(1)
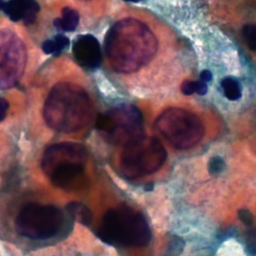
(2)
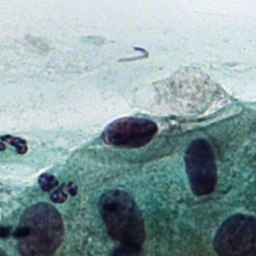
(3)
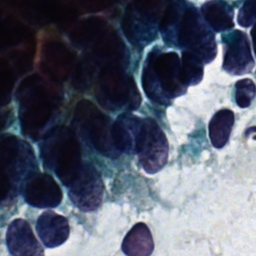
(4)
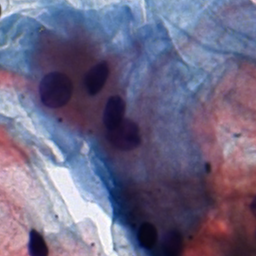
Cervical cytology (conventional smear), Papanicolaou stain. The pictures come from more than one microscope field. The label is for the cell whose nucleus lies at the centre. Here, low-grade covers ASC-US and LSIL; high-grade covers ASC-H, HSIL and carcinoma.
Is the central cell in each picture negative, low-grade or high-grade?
Image 1: high-grade range, ASC-H to squamous cell carcinoma
Image 2: high-grade range, ASC-H to squamous cell carcinoma
Image 3: high-grade range, ASC-H to squamous cell carcinoma
Image 4: negative (NILM)